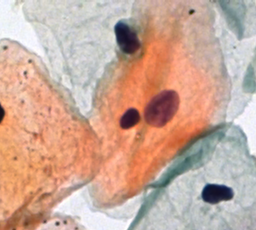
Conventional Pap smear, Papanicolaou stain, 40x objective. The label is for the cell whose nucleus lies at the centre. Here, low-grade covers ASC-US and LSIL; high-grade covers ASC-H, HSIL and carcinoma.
Interpretation: negative (NILM).